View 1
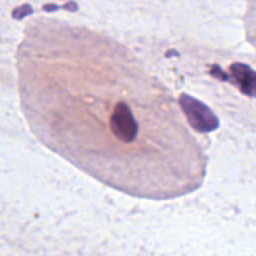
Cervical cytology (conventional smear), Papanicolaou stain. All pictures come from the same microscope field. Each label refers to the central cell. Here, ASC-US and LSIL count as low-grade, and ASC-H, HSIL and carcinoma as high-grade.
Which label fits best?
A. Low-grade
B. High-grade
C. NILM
C. NILM
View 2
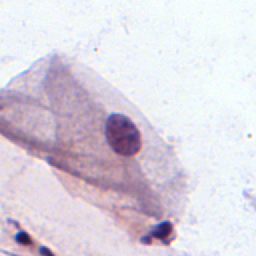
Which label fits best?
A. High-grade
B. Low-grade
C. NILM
C. NILM